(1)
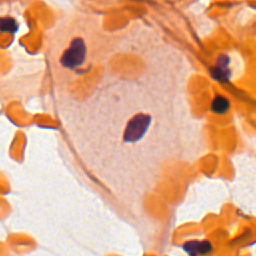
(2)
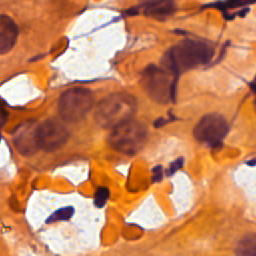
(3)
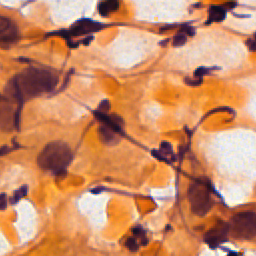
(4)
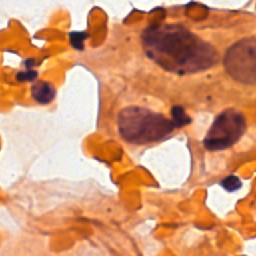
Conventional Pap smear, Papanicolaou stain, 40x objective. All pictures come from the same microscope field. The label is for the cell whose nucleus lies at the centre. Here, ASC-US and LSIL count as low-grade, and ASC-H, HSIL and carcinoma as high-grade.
Image 1: negative for intraepithelial lesion or malignancy (NILM)
Image 2: negative for intraepithelial lesion or malignancy (NILM)
Image 3: negative for intraepithelial lesion or malignancy (NILM)
Image 4: low-grade (ASC-US or LSIL)